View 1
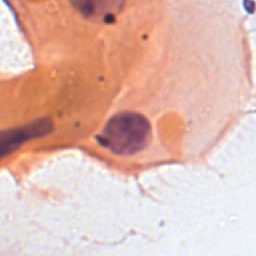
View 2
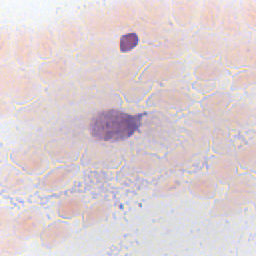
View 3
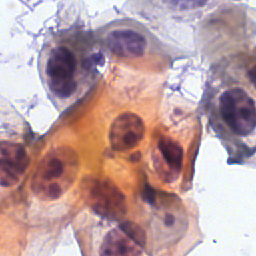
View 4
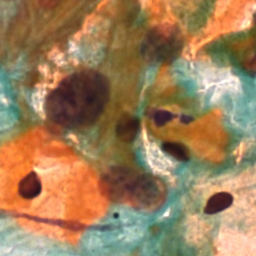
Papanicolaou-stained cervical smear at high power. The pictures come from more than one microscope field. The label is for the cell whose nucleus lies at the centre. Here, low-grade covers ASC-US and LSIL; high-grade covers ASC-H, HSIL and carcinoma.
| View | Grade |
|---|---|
| 1 | low-grade (ASC-US or LSIL) |
| 2 | negative (NILM) |
| 3 | low-grade (ASC-US or LSIL) |
| 4 | negative (NILM) |